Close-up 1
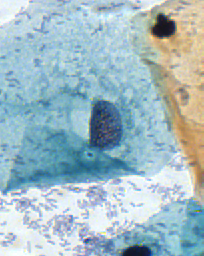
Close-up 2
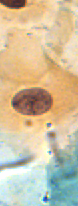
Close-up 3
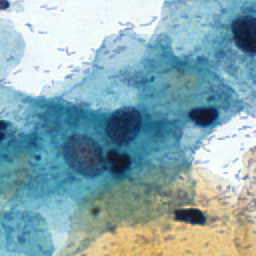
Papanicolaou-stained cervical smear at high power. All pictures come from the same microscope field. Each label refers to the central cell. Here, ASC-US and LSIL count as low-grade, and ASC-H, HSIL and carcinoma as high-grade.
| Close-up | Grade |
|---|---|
| 1 | negative (NILM) |
| 2 | negative (NILM) |
| 3 | negative (NILM) |